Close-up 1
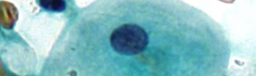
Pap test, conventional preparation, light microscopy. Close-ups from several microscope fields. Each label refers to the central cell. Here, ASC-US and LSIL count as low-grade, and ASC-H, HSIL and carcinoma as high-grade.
Grade: negative for intraepithelial lesion or malignancy (NILM)
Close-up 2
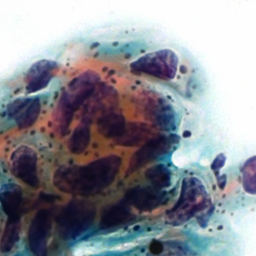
Grade: high-grade (ASC-H or worse)
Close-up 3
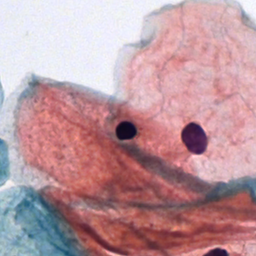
Grade: negative for intraepithelial lesion or malignancy (NILM)
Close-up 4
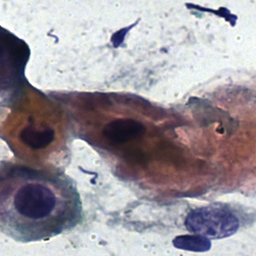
Grade: low-grade range, ASC-US to LSIL
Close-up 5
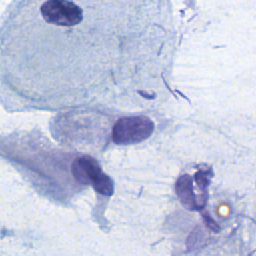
Grade: negative for intraepithelial lesion or malignancy (NILM)